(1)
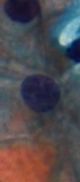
Pap test, conventional preparation, light microscopy.
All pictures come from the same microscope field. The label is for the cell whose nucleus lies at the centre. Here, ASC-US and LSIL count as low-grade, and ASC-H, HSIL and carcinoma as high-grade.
Classified as negative for intraepithelial lesion or malignancy (NILM).
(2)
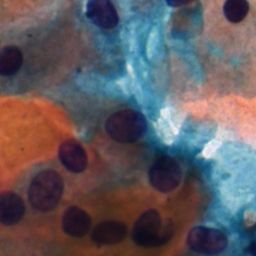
Classified as negative for intraepithelial lesion or malignancy (NILM).
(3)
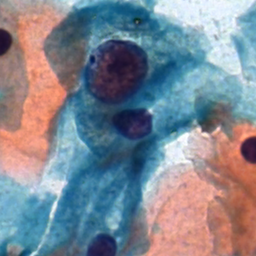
Negative for intraepithelial lesion or malignancy (NILM).